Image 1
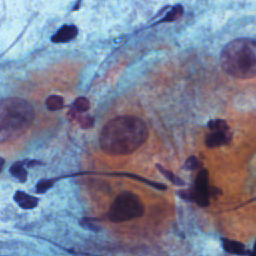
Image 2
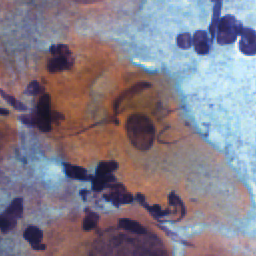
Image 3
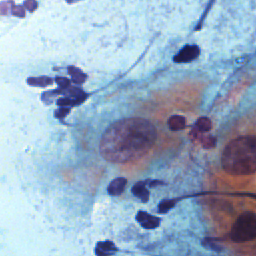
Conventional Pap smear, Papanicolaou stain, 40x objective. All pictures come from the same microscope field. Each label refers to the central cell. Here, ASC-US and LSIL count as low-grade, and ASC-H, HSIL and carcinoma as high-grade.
Image 1: negative (NILM)
Image 2: negative (NILM)
Image 3: negative (NILM)